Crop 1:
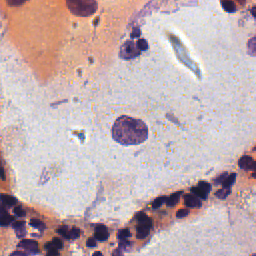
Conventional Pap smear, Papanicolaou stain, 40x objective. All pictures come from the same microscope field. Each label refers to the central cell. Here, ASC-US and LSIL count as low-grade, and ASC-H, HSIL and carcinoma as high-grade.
{"grade": "NILM"}
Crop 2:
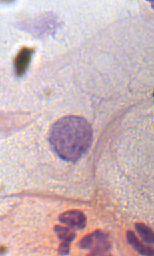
{"grade": "NILM"}
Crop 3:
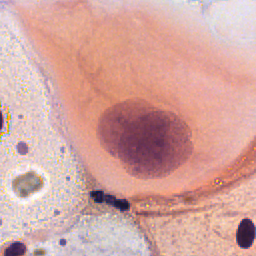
{"grade": "low-grade"}
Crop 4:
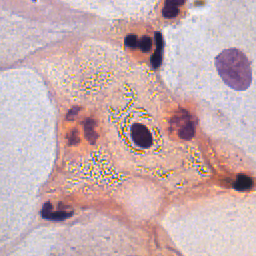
{"grade": "NILM"}
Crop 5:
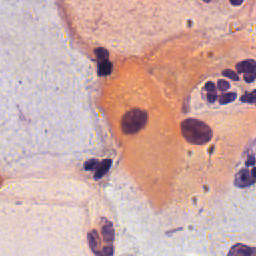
{"grade": "NILM"}
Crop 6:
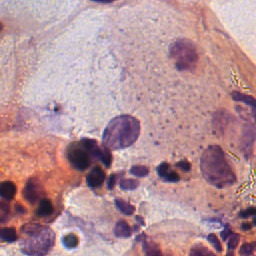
{"grade": "NILM"}